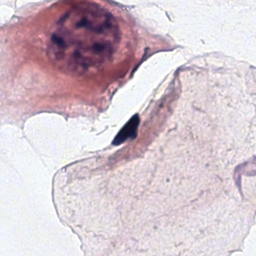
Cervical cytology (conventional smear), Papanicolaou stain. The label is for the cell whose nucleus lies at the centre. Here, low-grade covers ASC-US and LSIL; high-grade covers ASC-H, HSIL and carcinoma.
Negative for intraepithelial lesion or malignancy (NILM).